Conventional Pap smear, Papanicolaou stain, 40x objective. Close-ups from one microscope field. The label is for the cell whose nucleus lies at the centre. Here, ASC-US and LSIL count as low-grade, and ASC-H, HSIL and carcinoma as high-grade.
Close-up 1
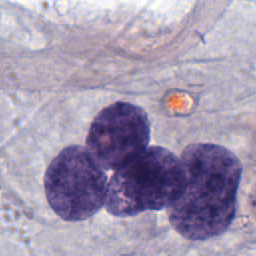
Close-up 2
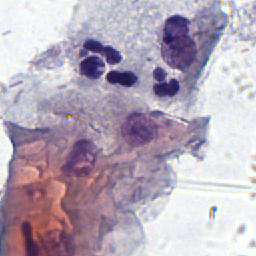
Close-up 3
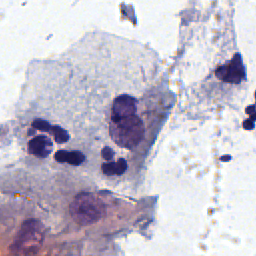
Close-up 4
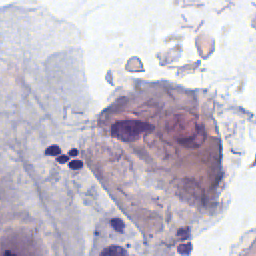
Close-up 1: low-grade
Close-up 2: NILM
Close-up 3: NILM
Close-up 4: NILM